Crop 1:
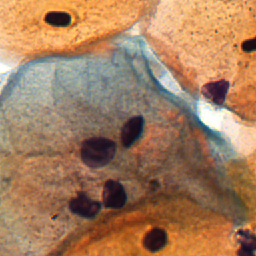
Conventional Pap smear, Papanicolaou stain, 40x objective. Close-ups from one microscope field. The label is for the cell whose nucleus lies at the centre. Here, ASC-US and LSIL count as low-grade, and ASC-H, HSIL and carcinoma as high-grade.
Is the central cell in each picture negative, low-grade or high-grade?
Read as negative (NILM).
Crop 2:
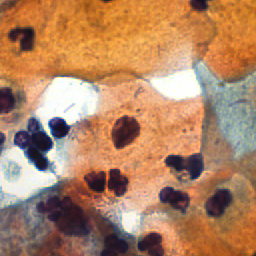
Read as negative (NILM).